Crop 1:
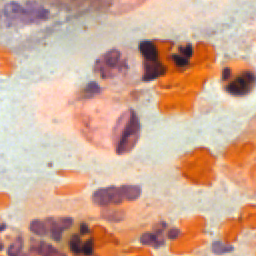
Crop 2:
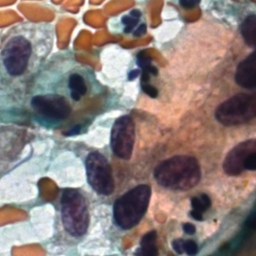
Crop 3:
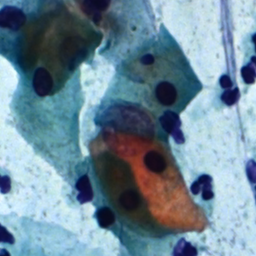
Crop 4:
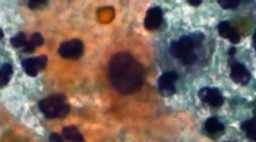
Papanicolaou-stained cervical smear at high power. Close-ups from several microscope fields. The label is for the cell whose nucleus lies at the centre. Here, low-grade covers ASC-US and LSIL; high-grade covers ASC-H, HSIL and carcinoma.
{"crop_1": "NILM", "crop_2": "high-grade", "crop_3": "low-grade", "crop_4": "low-grade"}